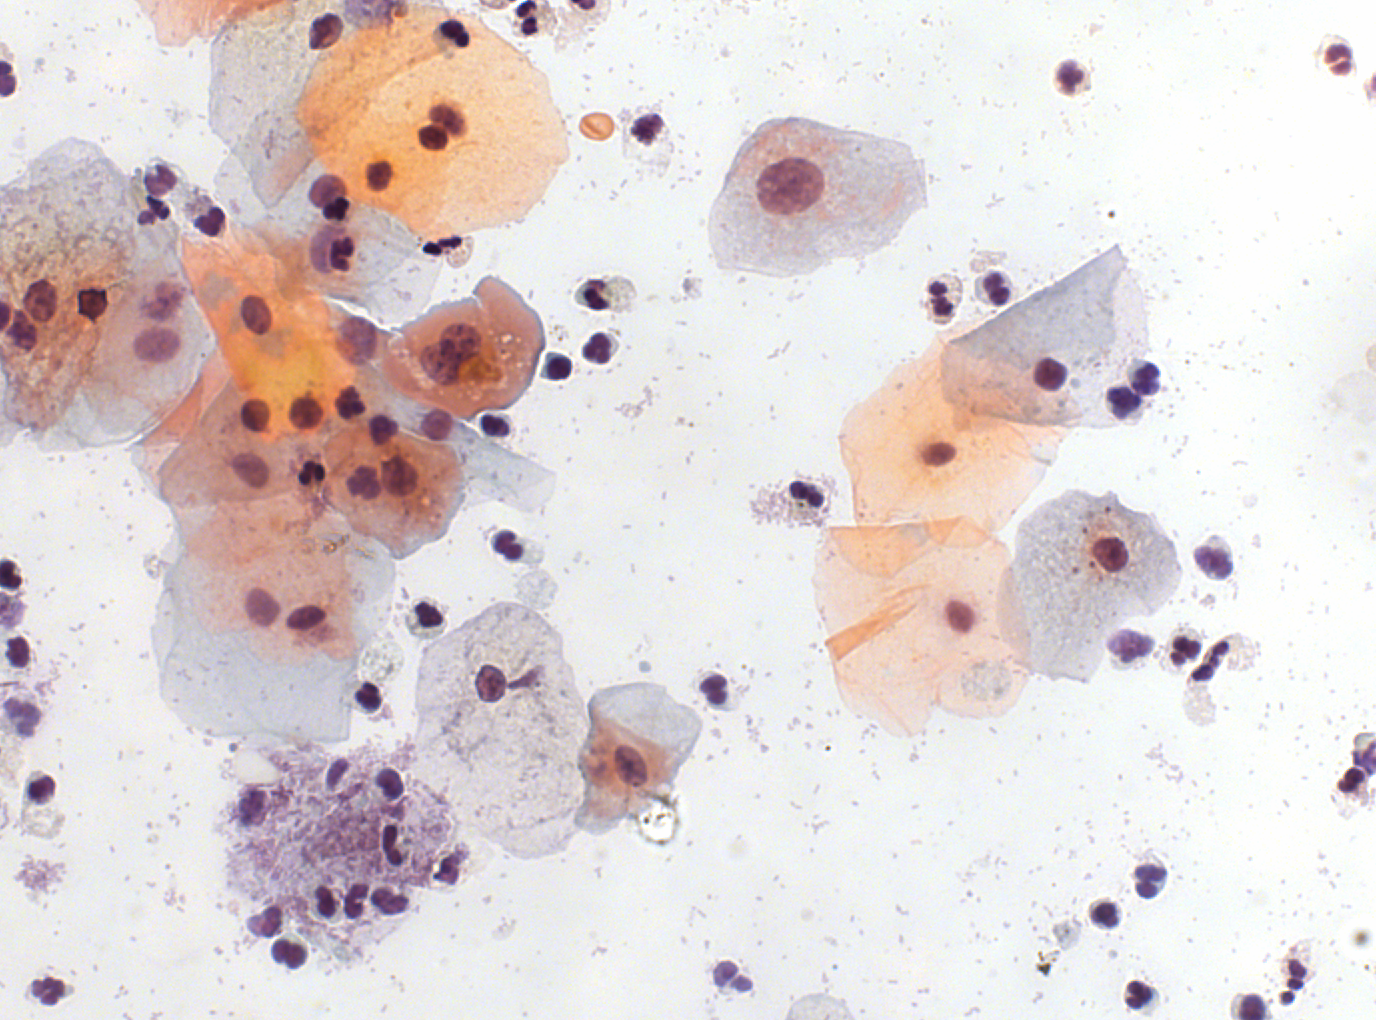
Conventional Pap smear, Papanicolaou stain, 40x objective.
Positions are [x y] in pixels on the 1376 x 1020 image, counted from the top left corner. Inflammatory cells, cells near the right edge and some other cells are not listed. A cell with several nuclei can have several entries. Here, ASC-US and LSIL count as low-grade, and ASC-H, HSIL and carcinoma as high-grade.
- [328 33]: NILM
- [439 132]: NILM
- [789 182]: low-grade
- [319 192]: NILM
- [330 257]: NILM
- [164 299]: NILM
- [94 302]: NILM
- [37 304]: NILM
- [249 319]: NILM
- [353 327]: NILM
- [464 339]: low-grade
- [157 340]: NILM
- [444 357]: low-grade
- [1055 363]: NILM
- [307 410]: NILM
- [254 414]: NILM
- [442 424]: NILM
- [937 456]: NILM
- [257 464]: NILM
- [400 469]: NILM
- [1107 549]: NILM
- [257 602]: NILM
- [962 615]: NILM
- [309 619]: NILM
- [494 677]: NILM
- [629 764]: NILM
Listed nuclei by grade: 23 NILM and 3 low-grade.
Highest grade among these cells: atypical or low-grade squamous change (ASC-US or LSIL).